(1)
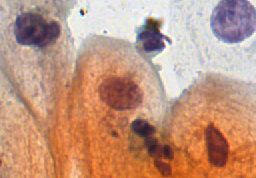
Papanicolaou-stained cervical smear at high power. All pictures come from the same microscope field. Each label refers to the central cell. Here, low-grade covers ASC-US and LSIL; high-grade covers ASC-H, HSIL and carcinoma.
Grade: negative for intraepithelial lesion or malignancy (NILM)
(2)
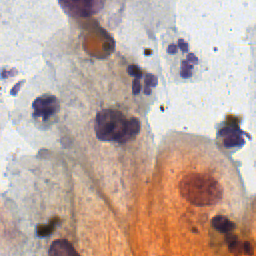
Grade: negative for intraepithelial lesion or malignancy (NILM)
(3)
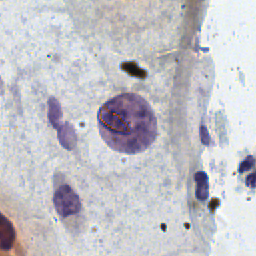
Grade: low-grade (ASC-US or LSIL)
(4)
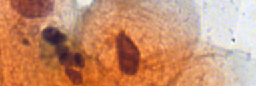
Grade: negative for intraepithelial lesion or malignancy (NILM)
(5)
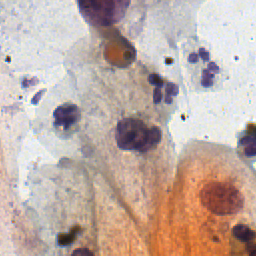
Grade: negative for intraepithelial lesion or malignancy (NILM)
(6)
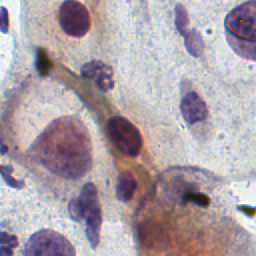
Grade: negative for intraepithelial lesion or malignancy (NILM)
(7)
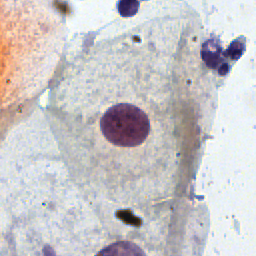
Grade: low-grade (ASC-US or LSIL)
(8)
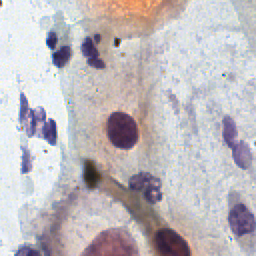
Grade: negative for intraepithelial lesion or malignancy (NILM)